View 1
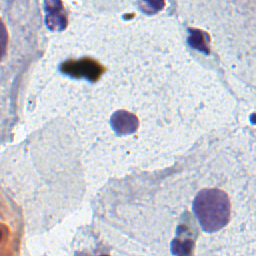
Papanicolaou-stained cervical smear at high power.
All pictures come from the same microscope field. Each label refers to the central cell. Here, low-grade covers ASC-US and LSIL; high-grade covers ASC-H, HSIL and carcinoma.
Grade: negative (NILM)
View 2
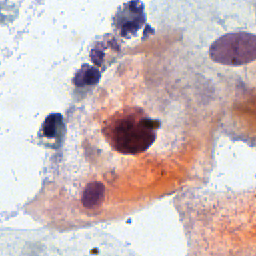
Grade: atypical or low-grade squamous change (ASC-US or LSIL)
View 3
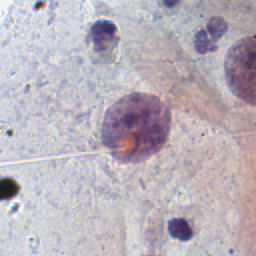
Grade: atypical or low-grade squamous change (ASC-US or LSIL)
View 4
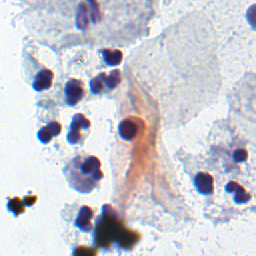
Grade: negative (NILM)